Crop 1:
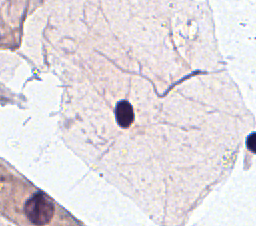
Pap test, conventional preparation, light microscopy.
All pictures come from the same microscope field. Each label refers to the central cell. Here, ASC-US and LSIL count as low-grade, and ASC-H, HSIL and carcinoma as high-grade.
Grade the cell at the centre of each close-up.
Read as negative for intraepithelial lesion or malignancy (NILM).
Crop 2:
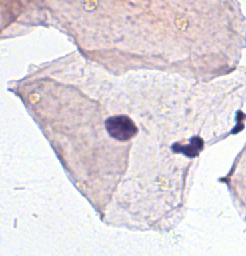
Classified as negative for intraepithelial lesion or malignancy (NILM).
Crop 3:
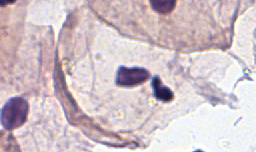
Seen here: negative for intraepithelial lesion or malignancy (NILM).
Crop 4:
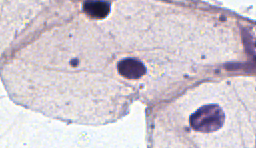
Classified as negative for intraepithelial lesion or malignancy (NILM).
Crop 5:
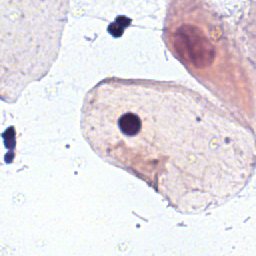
Seen here: negative for intraepithelial lesion or malignancy (NILM).
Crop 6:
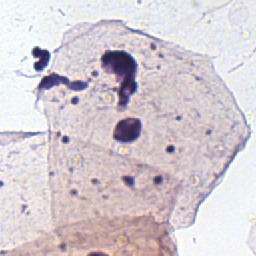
Classified as negative for intraepithelial lesion or malignancy (NILM).